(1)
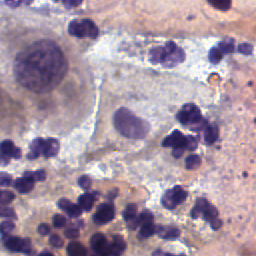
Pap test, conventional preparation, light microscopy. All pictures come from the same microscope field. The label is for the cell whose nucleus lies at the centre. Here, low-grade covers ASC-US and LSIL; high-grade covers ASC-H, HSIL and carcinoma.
Interpretation: negative (NILM).
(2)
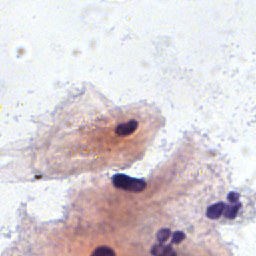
Negative (NILM).
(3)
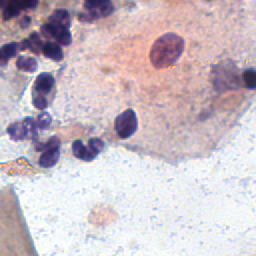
Negative (NILM).